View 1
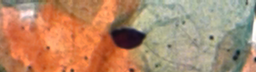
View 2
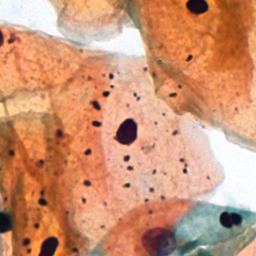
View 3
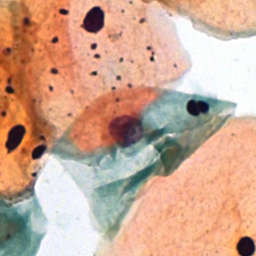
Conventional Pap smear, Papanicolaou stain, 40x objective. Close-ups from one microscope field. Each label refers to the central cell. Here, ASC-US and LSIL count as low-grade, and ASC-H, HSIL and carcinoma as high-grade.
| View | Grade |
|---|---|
| 1 | negative for intraepithelial lesion or malignancy (NILM) |
| 2 | negative for intraepithelial lesion or malignancy (NILM) |
| 3 | negative for intraepithelial lesion or malignancy (NILM) |